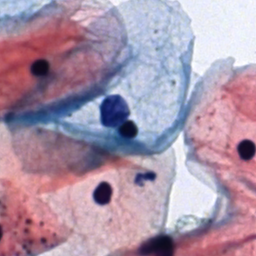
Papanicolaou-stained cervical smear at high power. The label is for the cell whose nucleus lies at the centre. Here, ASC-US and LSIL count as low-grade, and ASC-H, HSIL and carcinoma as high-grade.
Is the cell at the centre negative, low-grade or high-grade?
Read as negative for intraepithelial lesion or malignancy (NILM).